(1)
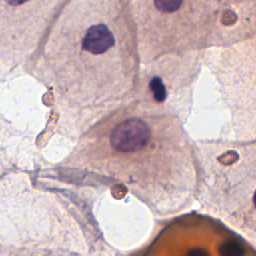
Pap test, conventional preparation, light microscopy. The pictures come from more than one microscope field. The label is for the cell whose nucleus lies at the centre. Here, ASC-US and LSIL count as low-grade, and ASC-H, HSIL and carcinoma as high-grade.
Seen here: NILM.
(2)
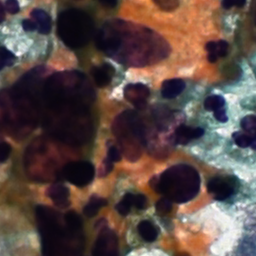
Read as high-grade (ASC-H or worse).
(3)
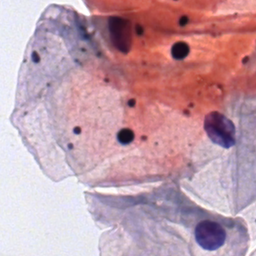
Classified as NILM.
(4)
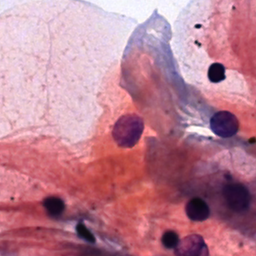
NILM.
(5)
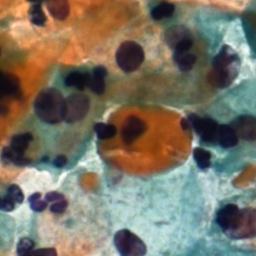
Seen here: NILM.
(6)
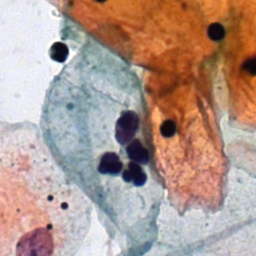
Interpretation: NILM.